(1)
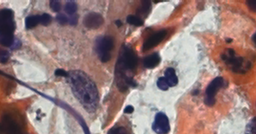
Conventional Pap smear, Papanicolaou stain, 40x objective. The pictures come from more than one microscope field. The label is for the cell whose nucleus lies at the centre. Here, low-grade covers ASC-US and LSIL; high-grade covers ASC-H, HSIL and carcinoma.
Seen here: high-grade (ASC-H or worse).
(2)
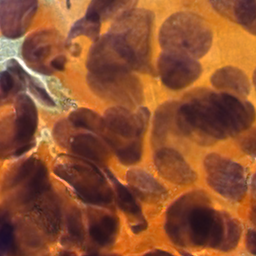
Seen here: high-grade (ASC-H or worse).
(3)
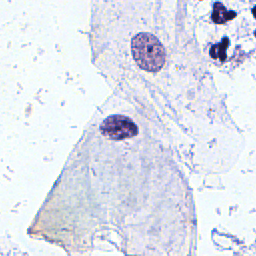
Negative (NILM).
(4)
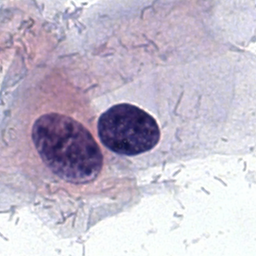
Seen here: low-grade (ASC-US or LSIL).
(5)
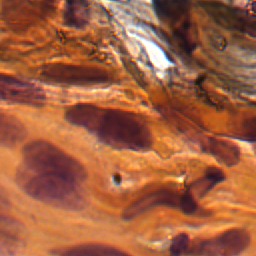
Read as low-grade (ASC-US or LSIL).